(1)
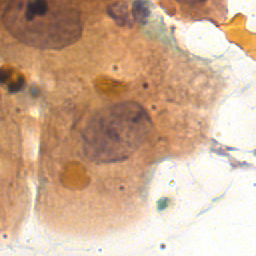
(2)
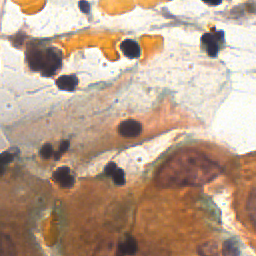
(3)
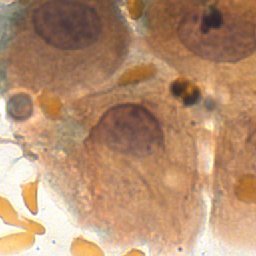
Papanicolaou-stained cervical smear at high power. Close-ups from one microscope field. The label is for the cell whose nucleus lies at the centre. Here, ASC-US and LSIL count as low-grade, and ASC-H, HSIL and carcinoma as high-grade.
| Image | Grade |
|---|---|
| 1 | atypical or low-grade squamous change (ASC-US or LSIL) |
| 2 | NILM |
| 3 | atypical or low-grade squamous change (ASC-US or LSIL) |